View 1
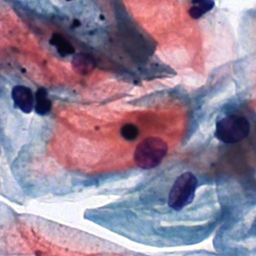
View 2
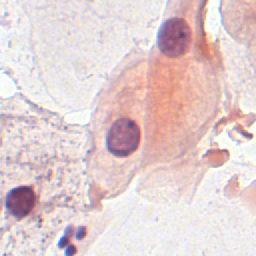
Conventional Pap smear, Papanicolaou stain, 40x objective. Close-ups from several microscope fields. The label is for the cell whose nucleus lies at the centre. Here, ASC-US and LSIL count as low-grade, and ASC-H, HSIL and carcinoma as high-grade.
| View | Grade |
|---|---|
| 1 | negative (NILM) |
| 2 | negative (NILM) |